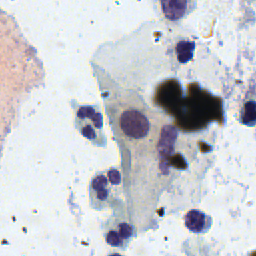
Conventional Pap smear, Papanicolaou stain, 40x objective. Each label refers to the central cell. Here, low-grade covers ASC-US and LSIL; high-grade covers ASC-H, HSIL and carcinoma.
Interpretation: negative for intraepithelial lesion or malignancy (NILM).